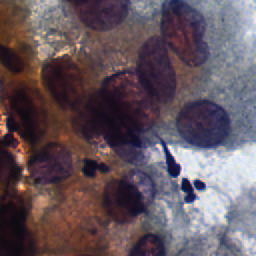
Cervical cytology (conventional smear), Papanicolaou stain.
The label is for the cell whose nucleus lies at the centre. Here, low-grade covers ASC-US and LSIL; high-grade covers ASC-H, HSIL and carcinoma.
{"grade": "high-grade"}